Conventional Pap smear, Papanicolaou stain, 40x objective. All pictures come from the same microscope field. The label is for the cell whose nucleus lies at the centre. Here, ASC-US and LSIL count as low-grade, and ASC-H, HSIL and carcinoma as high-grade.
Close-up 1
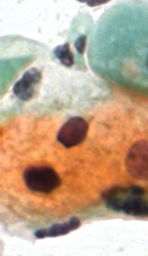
Interpretation: negative (NILM).
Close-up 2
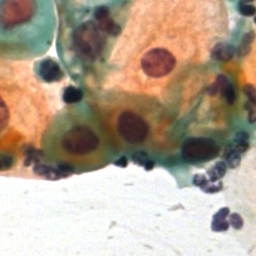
Negative (NILM).